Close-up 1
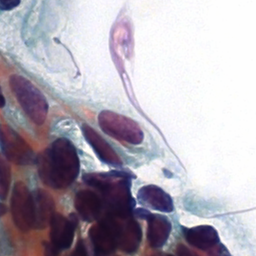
Conventional Pap smear, Papanicolaou stain, 40x objective.
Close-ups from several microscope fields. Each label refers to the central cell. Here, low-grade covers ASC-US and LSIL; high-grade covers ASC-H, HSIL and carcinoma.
{"grade": "high-grade"}
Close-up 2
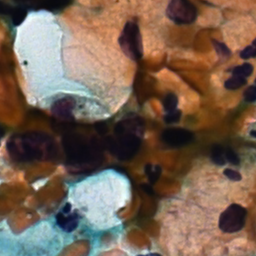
{"grade": "high-grade"}
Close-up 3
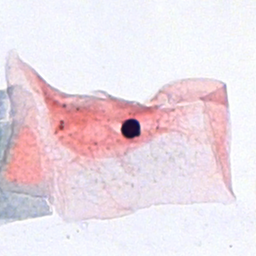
{"grade": "NILM"}
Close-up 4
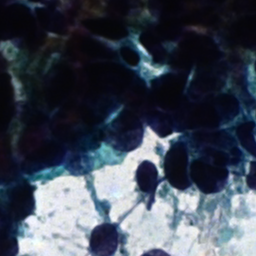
{"grade": "high-grade"}
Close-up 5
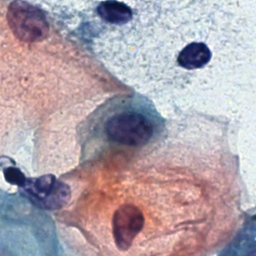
{"grade": "NILM"}